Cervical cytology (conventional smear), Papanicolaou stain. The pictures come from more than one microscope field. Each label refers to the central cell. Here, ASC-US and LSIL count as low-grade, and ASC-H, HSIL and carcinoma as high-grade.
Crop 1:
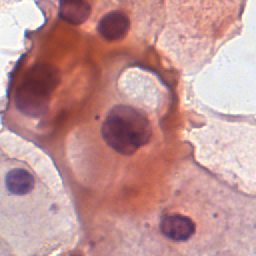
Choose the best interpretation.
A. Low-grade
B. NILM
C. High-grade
A. Low-grade
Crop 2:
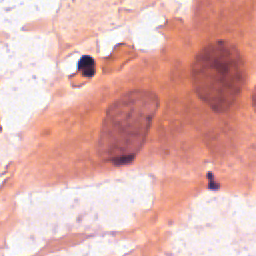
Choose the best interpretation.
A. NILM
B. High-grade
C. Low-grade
C. Low-grade
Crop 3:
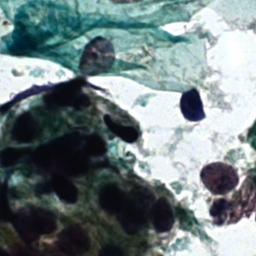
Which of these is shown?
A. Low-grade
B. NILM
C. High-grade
C. High-grade